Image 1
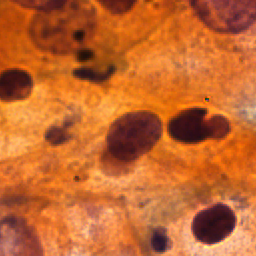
Conventional Pap smear, Papanicolaou stain, 40x objective.
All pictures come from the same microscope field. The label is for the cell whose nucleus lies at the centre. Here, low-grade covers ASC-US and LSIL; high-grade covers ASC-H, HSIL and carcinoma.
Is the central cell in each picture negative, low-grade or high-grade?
Seen here: low-grade.
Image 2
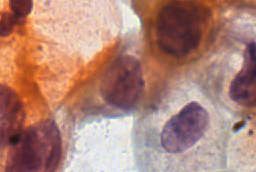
Interpretation: low-grade.
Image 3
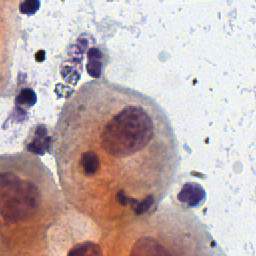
Low-grade.
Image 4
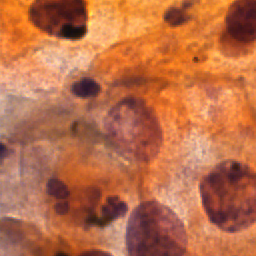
Seen here: low-grade.